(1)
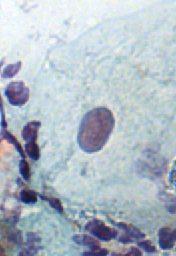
Cervical cytology (conventional smear), Papanicolaou stain.
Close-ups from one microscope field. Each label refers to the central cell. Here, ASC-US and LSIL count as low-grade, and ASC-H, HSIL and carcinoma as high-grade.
Grade: negative (NILM)
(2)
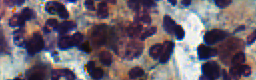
Grade: negative (NILM)
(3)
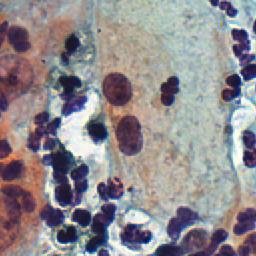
Grade: negative (NILM)
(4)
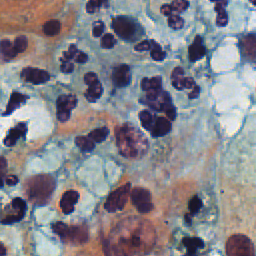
Grade: negative (NILM)
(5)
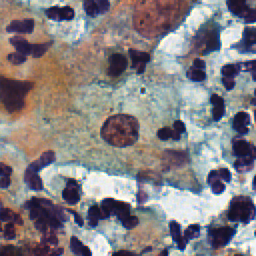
Grade: negative (NILM)